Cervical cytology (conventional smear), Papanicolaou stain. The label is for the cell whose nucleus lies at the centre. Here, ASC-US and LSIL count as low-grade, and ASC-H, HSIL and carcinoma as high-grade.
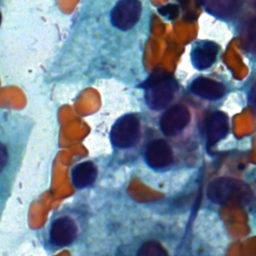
Grade: negative (NILM)